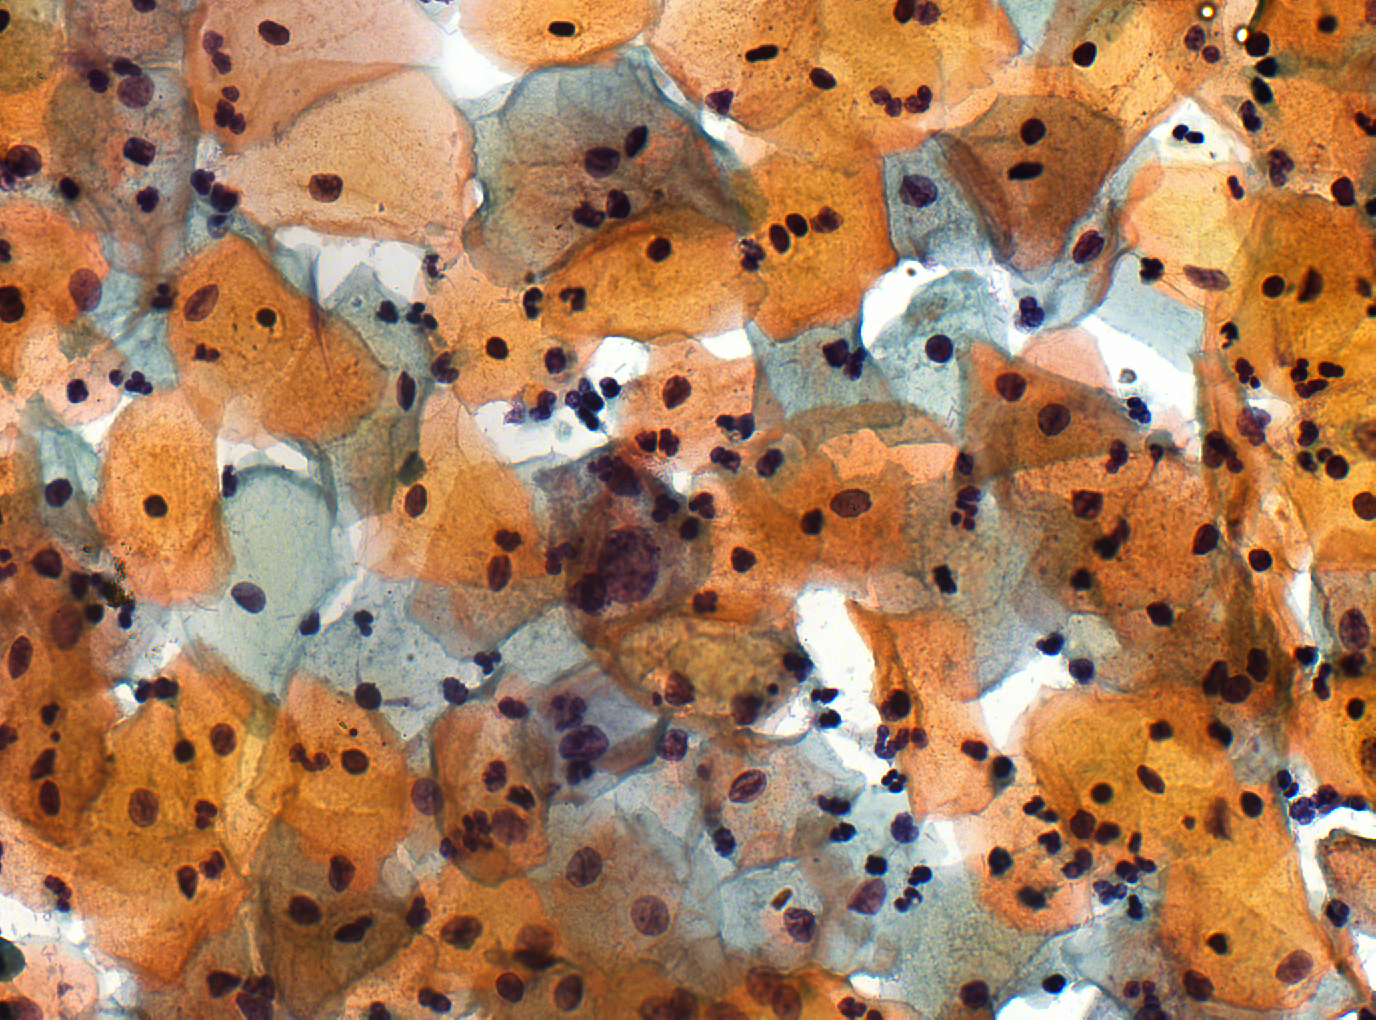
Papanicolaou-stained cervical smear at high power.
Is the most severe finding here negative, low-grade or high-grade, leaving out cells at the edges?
Low-grade (ASC-US or LSIL).
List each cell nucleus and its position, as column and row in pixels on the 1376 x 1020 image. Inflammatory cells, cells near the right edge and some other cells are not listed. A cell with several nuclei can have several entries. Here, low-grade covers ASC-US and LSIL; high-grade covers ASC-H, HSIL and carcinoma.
Low-grade range, ASC-US to LSIL: column 625, row 573
NILM: column 905, row 5; column 559, row 34; column 277, row 38; column 1193, row 39; column 1255, row 43; column 1083, row 53; column 134, row 74; column 828, row 79; column 1040, row 122; column 632, row 138; column 149, row 145; column 607, row 158; column 1033, row 163; column 13, row 165; column 328, row 182; column 909, row 198; column 624, row 199; column 802, row 228; column 784, row 240; column 659, row 245; column 1087, row 247; column 1210, row 277; column 1274, row 285; column 88, row 293; column 202, row 302; column 10, row 307; column 272, row 315; column 495, row 345; column 933, row 345; column 832, row 355; column 79, row 382; column 679, row 388; column 1015, row 388; column 405, row 393; column 1053, row 414; column 1248, row 414; column 1219, row 455; column 55, row 489; column 855, row 493; column 408, row 500; column 154, row 504; column 1085, row 507; column 812, row 513; column 1205, row 538; column 1260, row 557; column 748, row 558; column 50, row 560; column 492, row 570; column 1084, row 577; column 945, row 580; column 254, row 599; column 1160, row 613; column 63, row 626; column 24, row 652; column 1215, row 667; column 369, row 687; column 683, row 689; column 900, row 706; column 740, row 707; column 229, row 736; column 584, row 737; column 670, row 746; column 185, row 747; column 353, row 760; column 45, row 764; column 739, row 779; column 1157, row 785; column 1098, row 788; column 429, row 789; column 149, row 792; column 49, row 799; column 1254, row 799; column 1218, row 817; column 1088, row 819; column 513, row 826; column 577, row 862; column 195, row 870; column 339, row 871; column 870, row 895; column 304, row 906; column 663, row 907; column 464, row 925; column 353, row 926; column 805, row 930; column 543, row 940; column 225, row 980; column 977, row 982; column 564, row 985; column 765, row 985; column 1205, row 988; column 512, row 990; column 785, row 1001; column 22, row 1005